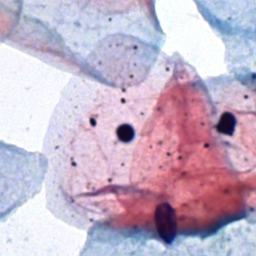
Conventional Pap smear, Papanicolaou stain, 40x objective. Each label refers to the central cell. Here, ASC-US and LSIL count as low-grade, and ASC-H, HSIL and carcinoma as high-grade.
Seen here: negative (NILM).